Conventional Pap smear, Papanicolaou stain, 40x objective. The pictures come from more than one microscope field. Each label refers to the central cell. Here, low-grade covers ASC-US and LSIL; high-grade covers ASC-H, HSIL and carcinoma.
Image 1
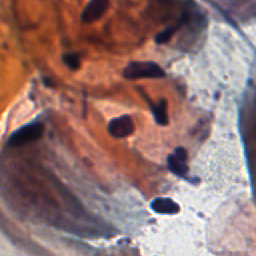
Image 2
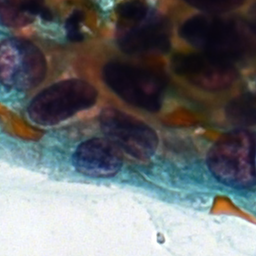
Image 1: NILM
Image 2: high-grade (ASC-H or worse)